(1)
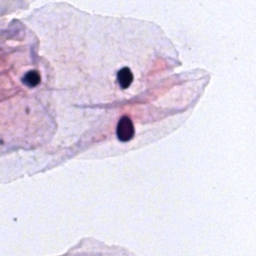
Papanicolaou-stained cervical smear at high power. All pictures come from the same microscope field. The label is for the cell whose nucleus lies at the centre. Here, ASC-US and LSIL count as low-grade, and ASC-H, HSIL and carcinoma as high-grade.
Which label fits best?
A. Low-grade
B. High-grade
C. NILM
C. NILM
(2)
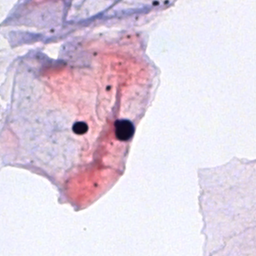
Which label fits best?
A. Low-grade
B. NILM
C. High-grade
B. NILM